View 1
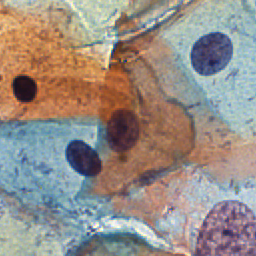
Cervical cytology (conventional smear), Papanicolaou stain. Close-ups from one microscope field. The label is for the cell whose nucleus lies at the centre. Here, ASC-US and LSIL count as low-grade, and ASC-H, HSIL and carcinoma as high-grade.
Interpretation: negative for intraepithelial lesion or malignancy (NILM).
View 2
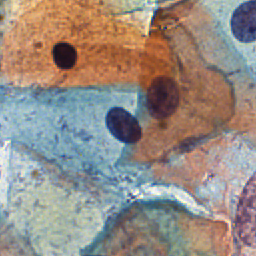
Interpretation: negative for intraepithelial lesion or malignancy (NILM).
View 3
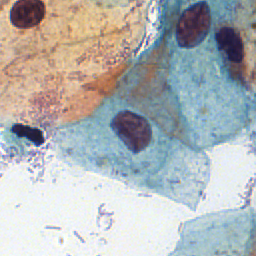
Interpretation: negative for intraepithelial lesion or malignancy (NILM).
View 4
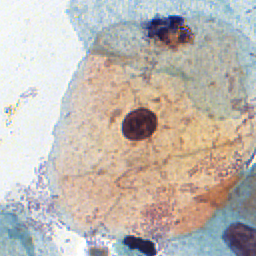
Classified as negative for intraepithelial lesion or malignancy (NILM).
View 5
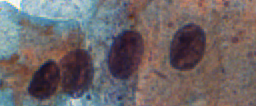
Read as negative for intraepithelial lesion or malignancy (NILM).